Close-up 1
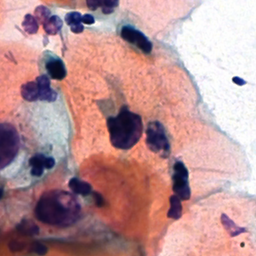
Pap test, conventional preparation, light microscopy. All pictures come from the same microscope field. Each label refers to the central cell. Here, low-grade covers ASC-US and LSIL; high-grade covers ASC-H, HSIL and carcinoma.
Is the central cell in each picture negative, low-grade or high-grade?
Seen here: low-grade.
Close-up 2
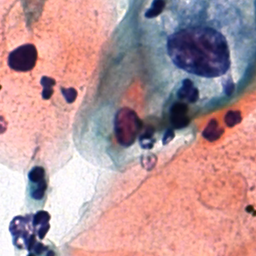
Classified as negative (NILM).
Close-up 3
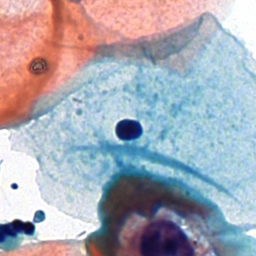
Read as negative (NILM).
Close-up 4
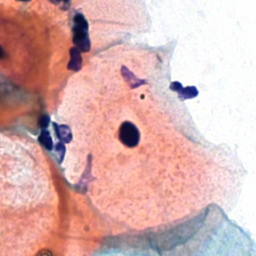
Interpretation: negative (NILM).
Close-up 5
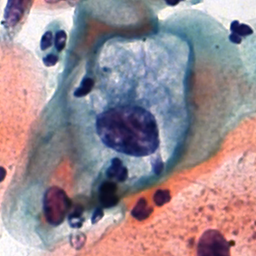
Low-grade.